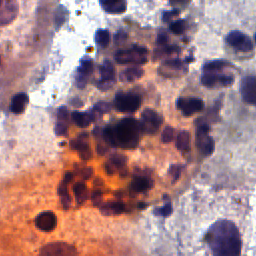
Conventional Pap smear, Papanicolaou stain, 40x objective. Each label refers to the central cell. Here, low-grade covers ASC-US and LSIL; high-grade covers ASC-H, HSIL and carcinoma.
Interpretation: negative (NILM).